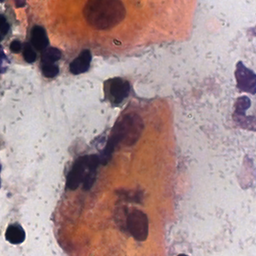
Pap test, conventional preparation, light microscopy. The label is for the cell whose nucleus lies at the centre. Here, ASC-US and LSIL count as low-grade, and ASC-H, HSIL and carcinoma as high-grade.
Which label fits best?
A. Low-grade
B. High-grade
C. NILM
C. NILM